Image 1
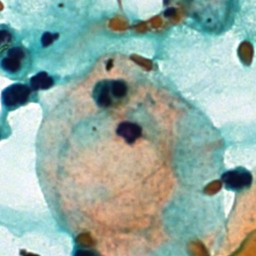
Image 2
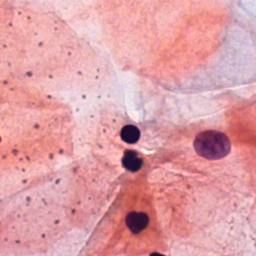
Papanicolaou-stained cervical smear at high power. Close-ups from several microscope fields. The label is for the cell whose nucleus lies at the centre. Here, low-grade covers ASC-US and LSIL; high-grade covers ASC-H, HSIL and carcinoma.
Image 1: negative for intraepithelial lesion or malignancy (NILM)
Image 2: negative for intraepithelial lesion or malignancy (NILM)